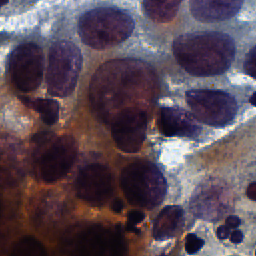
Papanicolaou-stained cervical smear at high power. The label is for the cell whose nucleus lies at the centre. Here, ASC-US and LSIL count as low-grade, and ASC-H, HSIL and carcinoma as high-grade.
Seen here: high-grade range, ASC-H to squamous cell carcinoma.